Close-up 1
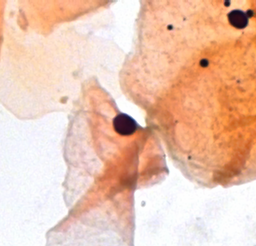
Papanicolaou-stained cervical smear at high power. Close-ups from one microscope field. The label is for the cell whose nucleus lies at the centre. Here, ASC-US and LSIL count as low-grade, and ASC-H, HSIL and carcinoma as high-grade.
NILM.
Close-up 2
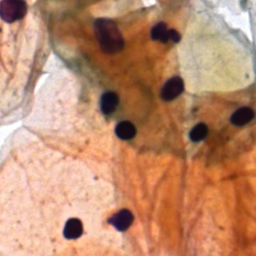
Interpretation: NILM.
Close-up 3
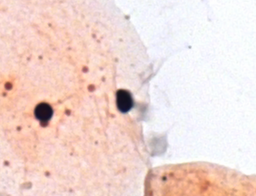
Classified as NILM.
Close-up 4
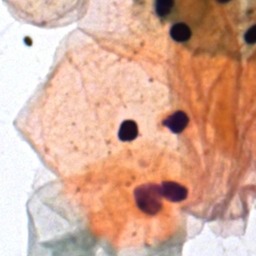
Interpretation: NILM.